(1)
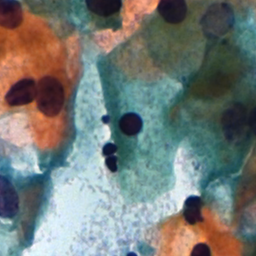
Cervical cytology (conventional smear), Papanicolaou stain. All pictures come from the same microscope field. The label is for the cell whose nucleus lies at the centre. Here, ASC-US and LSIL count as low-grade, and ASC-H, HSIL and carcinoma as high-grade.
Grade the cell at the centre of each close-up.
Seen here: negative for intraepithelial lesion or malignancy (NILM).
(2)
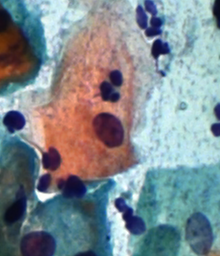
Seen here: negative for intraepithelial lesion or malignancy (NILM).
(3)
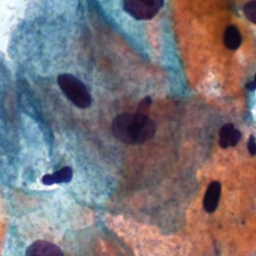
Classified as negative for intraepithelial lesion or malignancy (NILM).
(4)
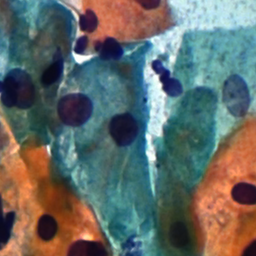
Classified as negative for intraepithelial lesion or malignancy (NILM).
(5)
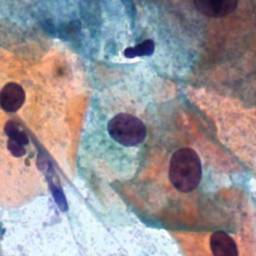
Negative for intraepithelial lesion or malignancy (NILM).
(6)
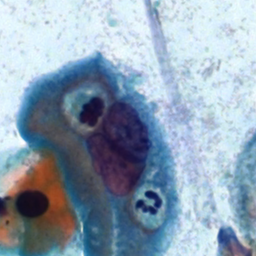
Read as low-grade (ASC-US or LSIL).
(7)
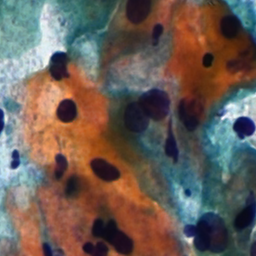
Classified as negative for intraepithelial lesion or malignancy (NILM).
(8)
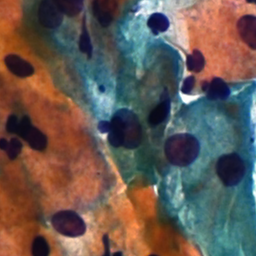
Read as negative for intraepithelial lesion or malignancy (NILM).